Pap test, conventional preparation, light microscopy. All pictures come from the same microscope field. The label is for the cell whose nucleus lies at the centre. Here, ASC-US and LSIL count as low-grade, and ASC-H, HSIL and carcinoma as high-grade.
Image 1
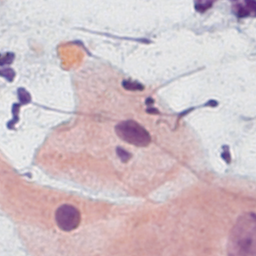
Classified as negative (NILM).
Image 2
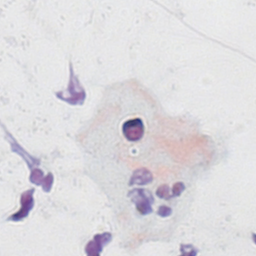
Seen here: negative (NILM).
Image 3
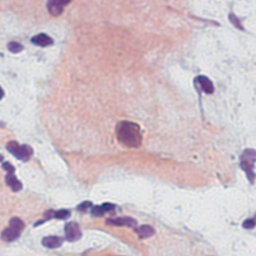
Interpretation: negative (NILM).
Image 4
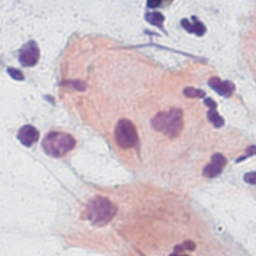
Interpretation: negative (NILM).
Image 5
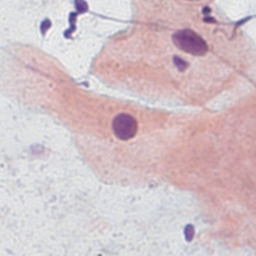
Seen here: negative (NILM).